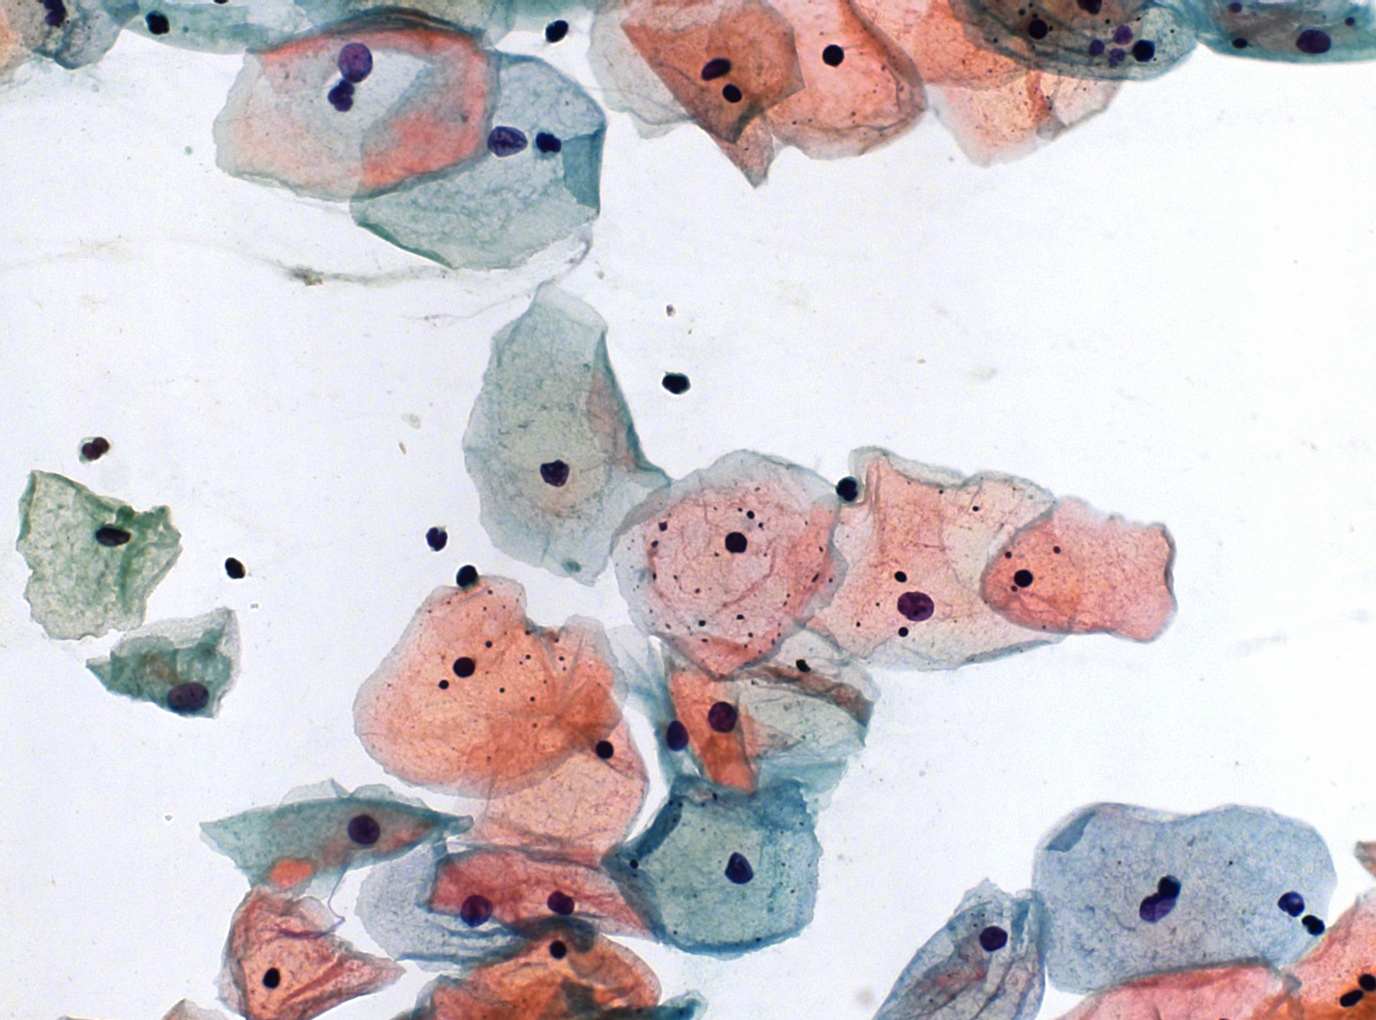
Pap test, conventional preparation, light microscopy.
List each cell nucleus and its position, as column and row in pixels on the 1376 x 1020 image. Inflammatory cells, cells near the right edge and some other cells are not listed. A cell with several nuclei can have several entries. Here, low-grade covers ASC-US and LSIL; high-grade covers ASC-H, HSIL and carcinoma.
- column 1041, row 27: NILM
- column 835, row 52: NILM
- column 356, row 58: NILM
- column 717, row 67: NILM
- column 735, row 94: NILM
- column 507, row 139: NILM
- column 558, row 469: NILM
- column 114, row 536: NILM
- column 737, row 540: NILM
- column 1024, row 578: NILM
- column 923, row 605: NILM
- column 469, row 665: NILM
- column 186, row 696: NILM
- column 726, row 719: NILM
- column 681, row 735: NILM
- column 606, row 751: NILM
- column 366, row 829: NILM
- column 745, row 868: NILM
- column 565, row 901: NILM
- column 473, row 903: NILM
- column 1156, row 903: NILM
- column 991, row 935: NILM
- column 561, row 952: NILM
- column 272, row 974: NILM
Highest grade among these cells: negative for intraepithelial lesion or malignancy (NILM).